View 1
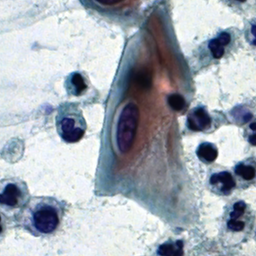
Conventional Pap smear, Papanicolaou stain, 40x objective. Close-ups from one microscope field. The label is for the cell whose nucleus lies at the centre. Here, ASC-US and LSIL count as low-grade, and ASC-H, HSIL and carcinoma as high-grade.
Grade: low-grade (ASC-US or LSIL)
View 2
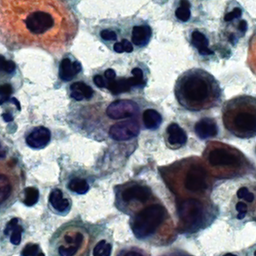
Grade: high-grade range, ASC-H to squamous cell carcinoma
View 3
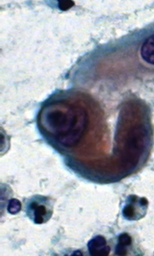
Grade: high-grade range, ASC-H to squamous cell carcinoma
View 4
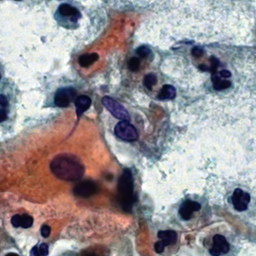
Grade: high-grade range, ASC-H to squamous cell carcinoma